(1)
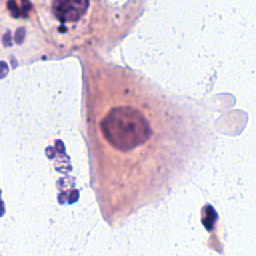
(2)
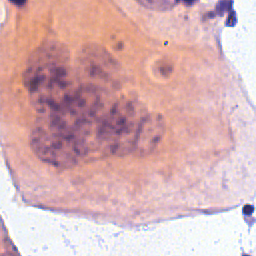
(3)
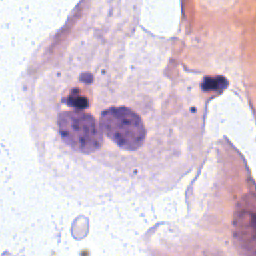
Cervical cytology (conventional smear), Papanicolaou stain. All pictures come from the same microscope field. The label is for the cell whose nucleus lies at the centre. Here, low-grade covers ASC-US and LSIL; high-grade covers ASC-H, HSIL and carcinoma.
Image 1: low-grade (ASC-US or LSIL)
Image 2: low-grade (ASC-US or LSIL)
Image 3: low-grade (ASC-US or LSIL)